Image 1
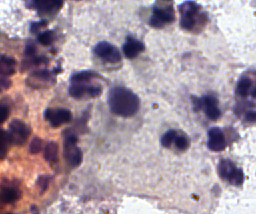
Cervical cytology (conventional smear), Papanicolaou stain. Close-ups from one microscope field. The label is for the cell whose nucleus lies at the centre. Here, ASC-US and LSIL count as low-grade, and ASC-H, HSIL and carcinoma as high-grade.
Read as negative (NILM).
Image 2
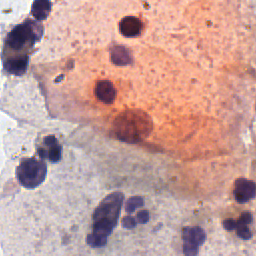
Classified as negative (NILM).
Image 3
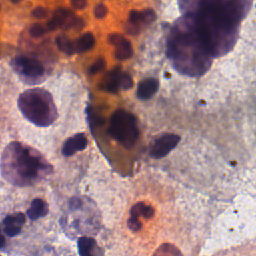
Classified as negative (NILM).
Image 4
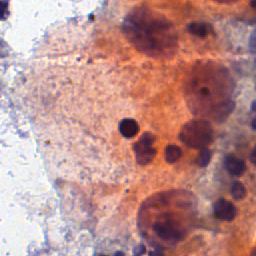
Seen here: negative (NILM).